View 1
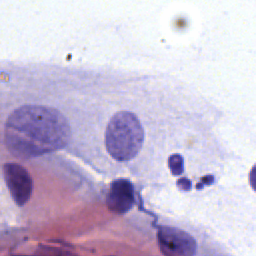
Papanicolaou-stained cervical smear at high power.
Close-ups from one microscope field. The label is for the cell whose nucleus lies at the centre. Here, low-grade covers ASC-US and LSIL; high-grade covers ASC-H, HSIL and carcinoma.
Seen here: negative (NILM).
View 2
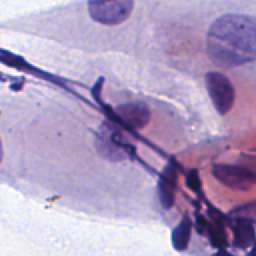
Read as negative (NILM).
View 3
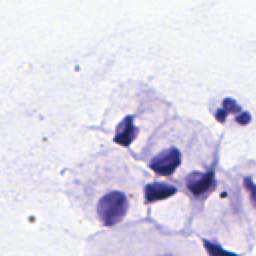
Interpretation: negative (NILM).